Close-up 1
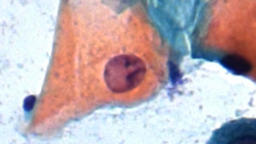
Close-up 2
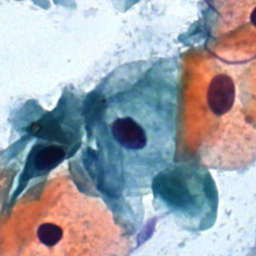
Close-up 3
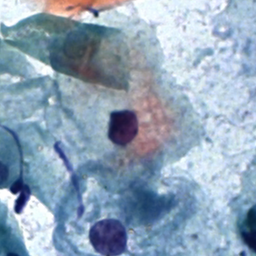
Cervical cytology (conventional smear), Papanicolaou stain.
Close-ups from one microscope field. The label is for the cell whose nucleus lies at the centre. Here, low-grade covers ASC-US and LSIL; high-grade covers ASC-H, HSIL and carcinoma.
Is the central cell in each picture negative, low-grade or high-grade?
Close-up 1: negative for intraepithelial lesion or malignancy (NILM)
Close-up 2: negative for intraepithelial lesion or malignancy (NILM)
Close-up 3: negative for intraepithelial lesion or malignancy (NILM)